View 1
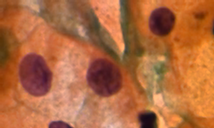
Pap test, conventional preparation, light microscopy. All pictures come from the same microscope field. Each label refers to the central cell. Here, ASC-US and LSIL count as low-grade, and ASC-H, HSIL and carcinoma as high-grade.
Grade: NILM
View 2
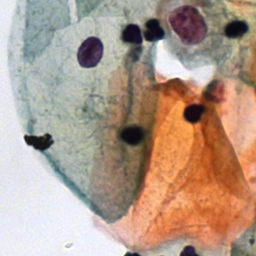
Grade: NILM
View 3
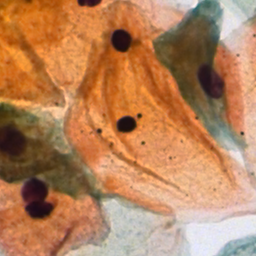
Grade: NILM
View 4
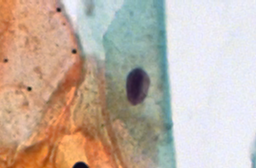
Grade: NILM
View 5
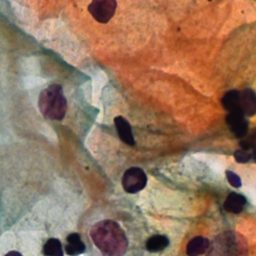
Grade: NILM
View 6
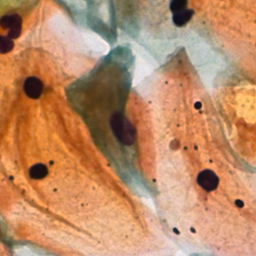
Grade: NILM